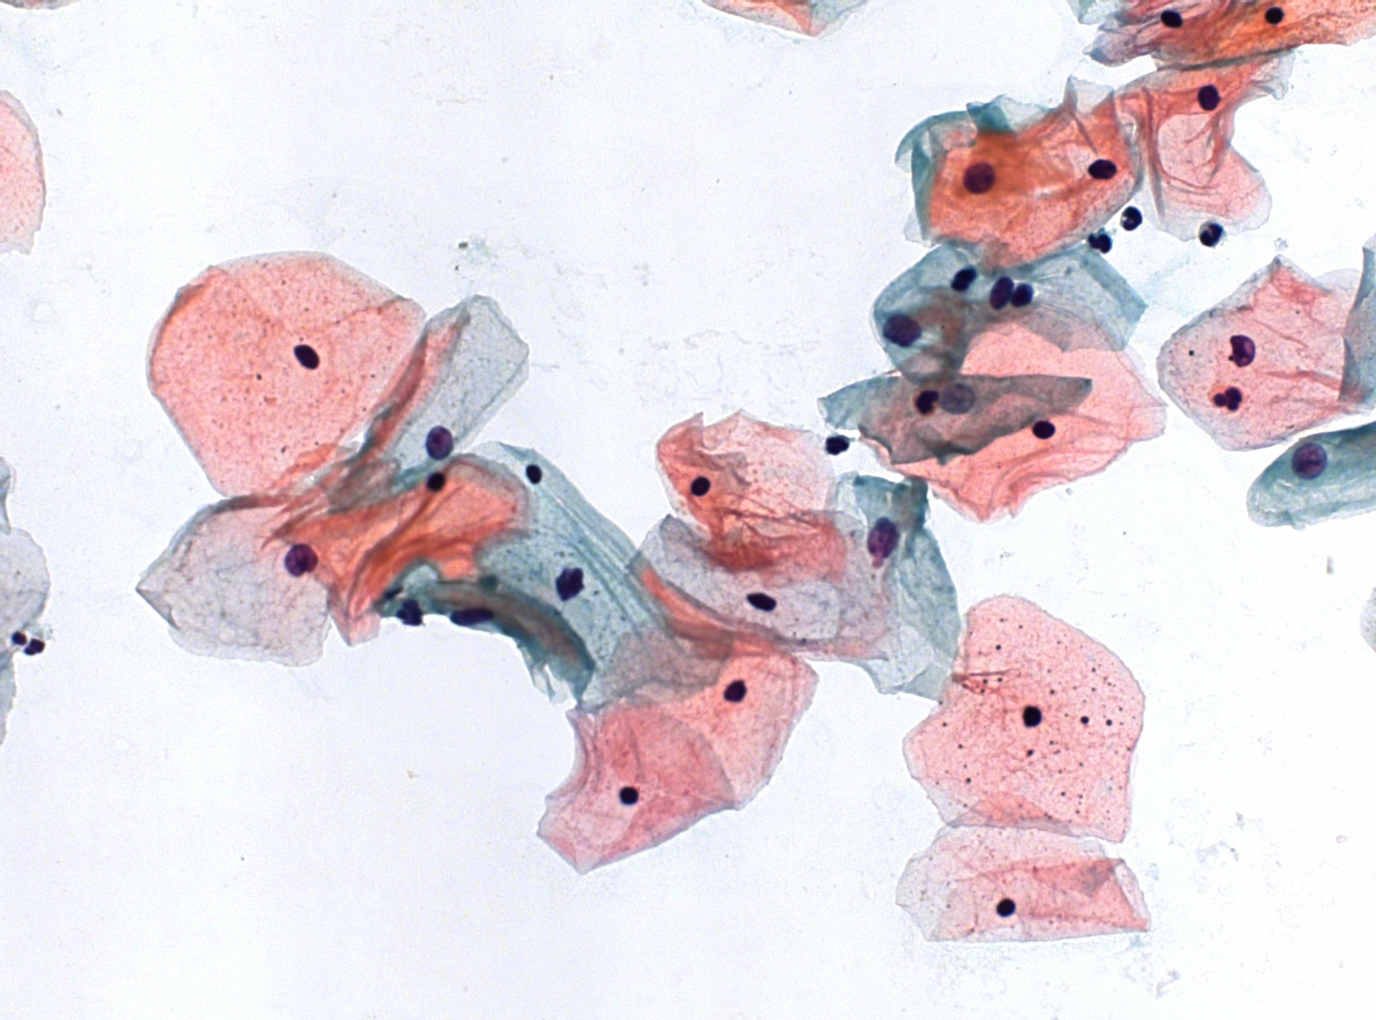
Conventional Pap smear, Papanicolaou stain, 40x objective.
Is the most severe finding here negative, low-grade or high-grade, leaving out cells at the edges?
Negative for intraepithelial lesion or malignancy (NILM).
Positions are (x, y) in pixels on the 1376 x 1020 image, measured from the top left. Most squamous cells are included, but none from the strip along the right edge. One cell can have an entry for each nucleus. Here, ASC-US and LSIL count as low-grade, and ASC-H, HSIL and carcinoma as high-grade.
1. NILM: (1276, 12)
2. NILM: (1173, 17)
3. NILM: (1209, 95)
4. NILM: (1104, 168)
5. NILM: (980, 176)
6. NILM: (1002, 292)
7. NILM: (1025, 293)
8. NILM: (904, 328)
9. NILM: (1245, 348)
10. NILM: (309, 354)
11. NILM: (961, 397)
12. NILM: (1049, 429)
13. NILM: (440, 441)
14. NILM: (536, 471)
15. NILM: (436, 484)
16. NILM: (698, 485)
17. NILM: (883, 540)
18. NILM: (301, 561)
19. NILM: (571, 582)
20. NILM: (764, 599)
21. NILM: (470, 615)
22. NILM: (740, 691)
23. NILM: (1034, 714)
24. NILM: (630, 794)
25. NILM: (1009, 906)
Listed nuclei by grade: 25 NILM.